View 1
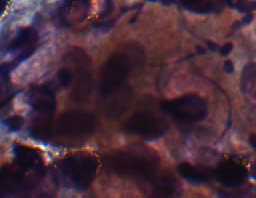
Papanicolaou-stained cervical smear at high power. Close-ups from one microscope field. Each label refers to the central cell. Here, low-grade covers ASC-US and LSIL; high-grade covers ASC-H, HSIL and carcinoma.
{"grade": "NILM"}
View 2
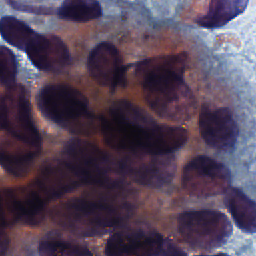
{"grade": "high-grade"}
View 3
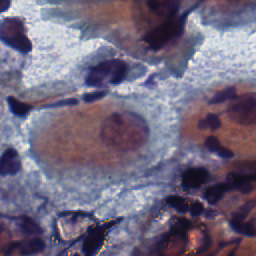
{"grade": "NILM"}
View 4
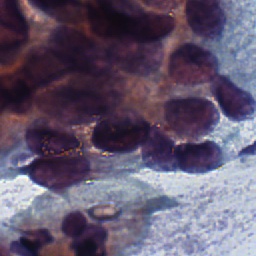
{"grade": "high-grade"}